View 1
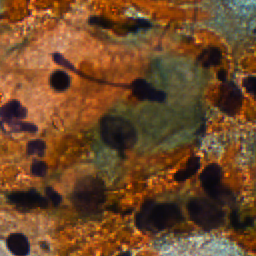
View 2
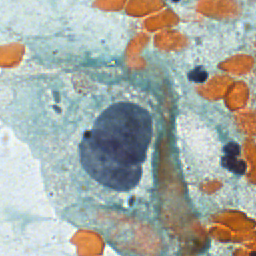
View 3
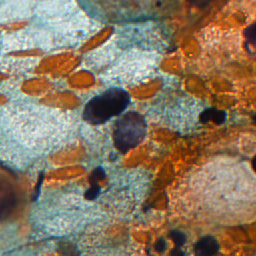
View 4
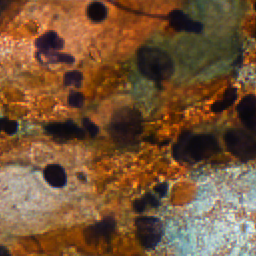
Conventional Pap smear, Papanicolaou stain, 40x objective.
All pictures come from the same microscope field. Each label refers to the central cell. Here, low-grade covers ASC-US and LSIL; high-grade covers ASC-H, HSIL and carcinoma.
{"view_1": "NILM", "view_2": "low-grade", "view_3": "NILM", "view_4": "NILM"}